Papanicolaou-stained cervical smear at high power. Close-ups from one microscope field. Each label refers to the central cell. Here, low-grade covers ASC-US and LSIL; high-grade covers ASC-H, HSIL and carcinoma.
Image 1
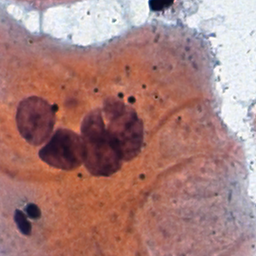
Read as atypical or low-grade squamous change (ASC-US or LSIL).
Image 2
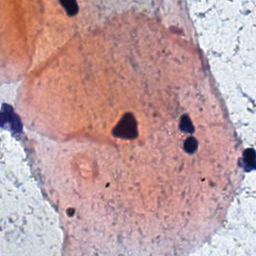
Classified as negative for intraepithelial lesion or malignancy (NILM).
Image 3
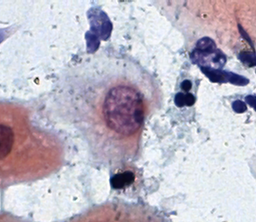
Classified as atypical or low-grade squamous change (ASC-US or LSIL).
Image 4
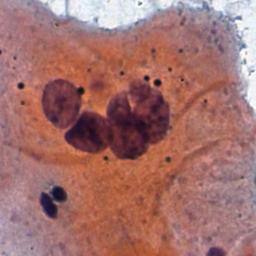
Classified as atypical or low-grade squamous change (ASC-US or LSIL).
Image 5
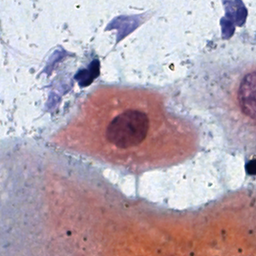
Atypical or low-grade squamous change (ASC-US or LSIL).